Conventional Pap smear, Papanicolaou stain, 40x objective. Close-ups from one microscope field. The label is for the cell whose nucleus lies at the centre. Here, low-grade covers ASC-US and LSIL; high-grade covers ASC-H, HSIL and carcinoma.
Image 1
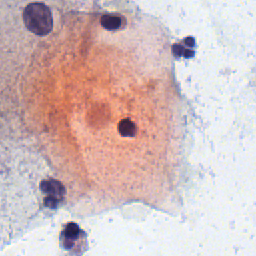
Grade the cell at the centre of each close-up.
Interpretation: NILM.
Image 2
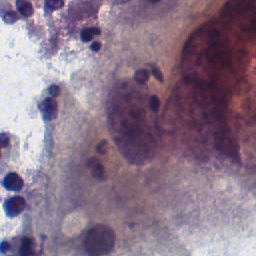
Classified as low-grade (ASC-US or LSIL).
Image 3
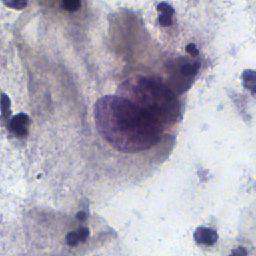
Low-grade (ASC-US or LSIL).
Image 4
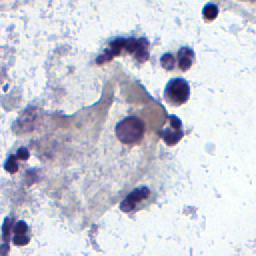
Read as NILM.
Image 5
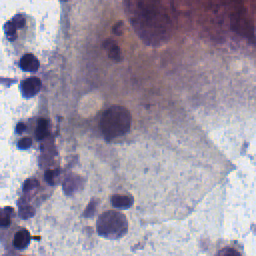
Classified as NILM.